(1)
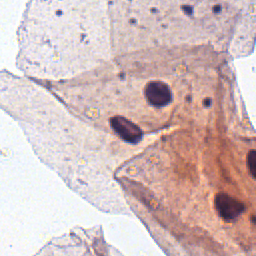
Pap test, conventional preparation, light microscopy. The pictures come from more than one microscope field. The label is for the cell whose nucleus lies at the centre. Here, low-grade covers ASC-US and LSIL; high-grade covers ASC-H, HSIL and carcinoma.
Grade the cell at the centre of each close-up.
Classified as negative (NILM).
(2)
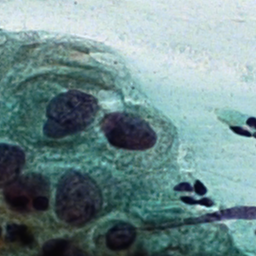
High-grade range, ASC-H to squamous cell carcinoma.
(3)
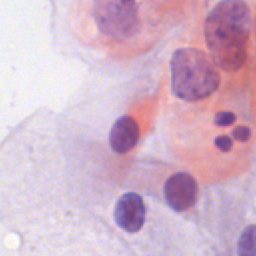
Classified as negative (NILM).
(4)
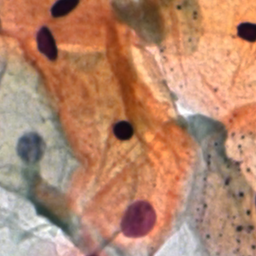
Seen here: negative (NILM).
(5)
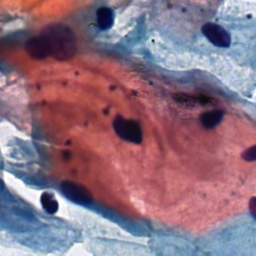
Read as negative (NILM).
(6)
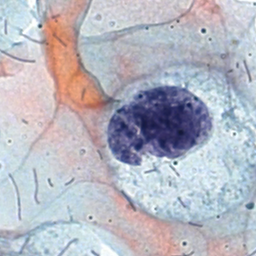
Low-grade.
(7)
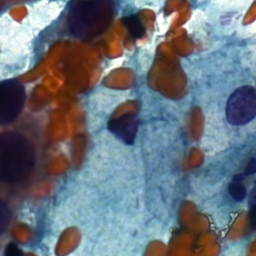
Negative (NILM).
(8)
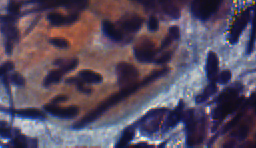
Seen here: negative (NILM).